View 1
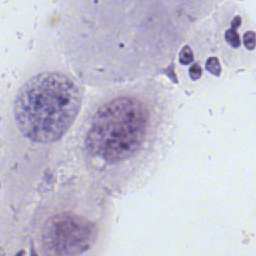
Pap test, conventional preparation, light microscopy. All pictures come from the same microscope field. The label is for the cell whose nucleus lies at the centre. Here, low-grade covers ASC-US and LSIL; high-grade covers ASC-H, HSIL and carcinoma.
Low-grade range, ASC-US to LSIL.
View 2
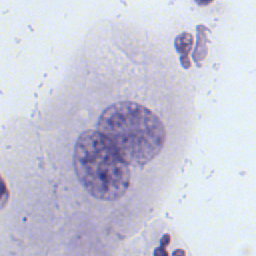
Read as low-grade range, ASC-US to LSIL.